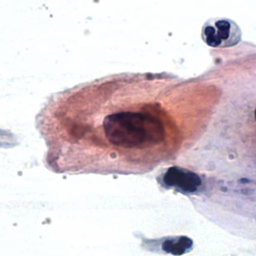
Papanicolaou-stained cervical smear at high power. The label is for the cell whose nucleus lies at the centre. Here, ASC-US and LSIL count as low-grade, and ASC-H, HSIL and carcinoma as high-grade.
Grade: low-grade (ASC-US or LSIL)